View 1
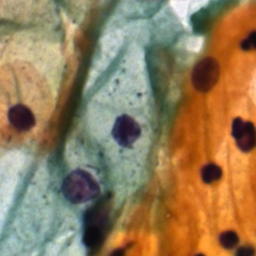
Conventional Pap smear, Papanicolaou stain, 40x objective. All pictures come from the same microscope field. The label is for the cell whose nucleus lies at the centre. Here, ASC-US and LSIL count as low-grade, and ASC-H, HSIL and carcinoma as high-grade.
Seen here: NILM.
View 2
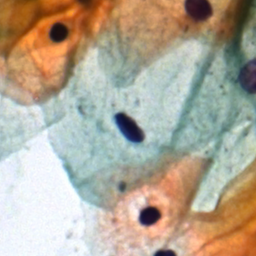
Interpretation: NILM.
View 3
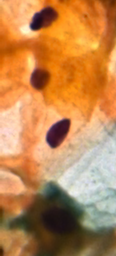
Read as NILM.
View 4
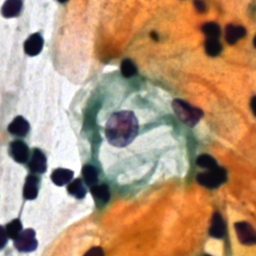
Read as NILM.
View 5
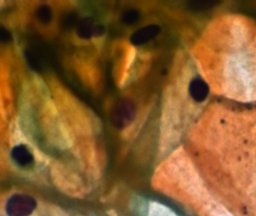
Seen here: NILM.
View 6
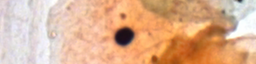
NILM.
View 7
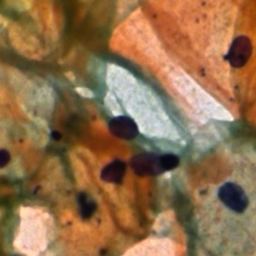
Interpretation: NILM.
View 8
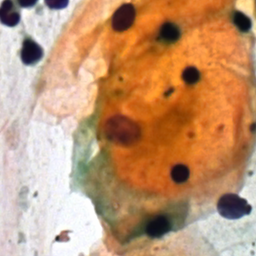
Read as NILM.